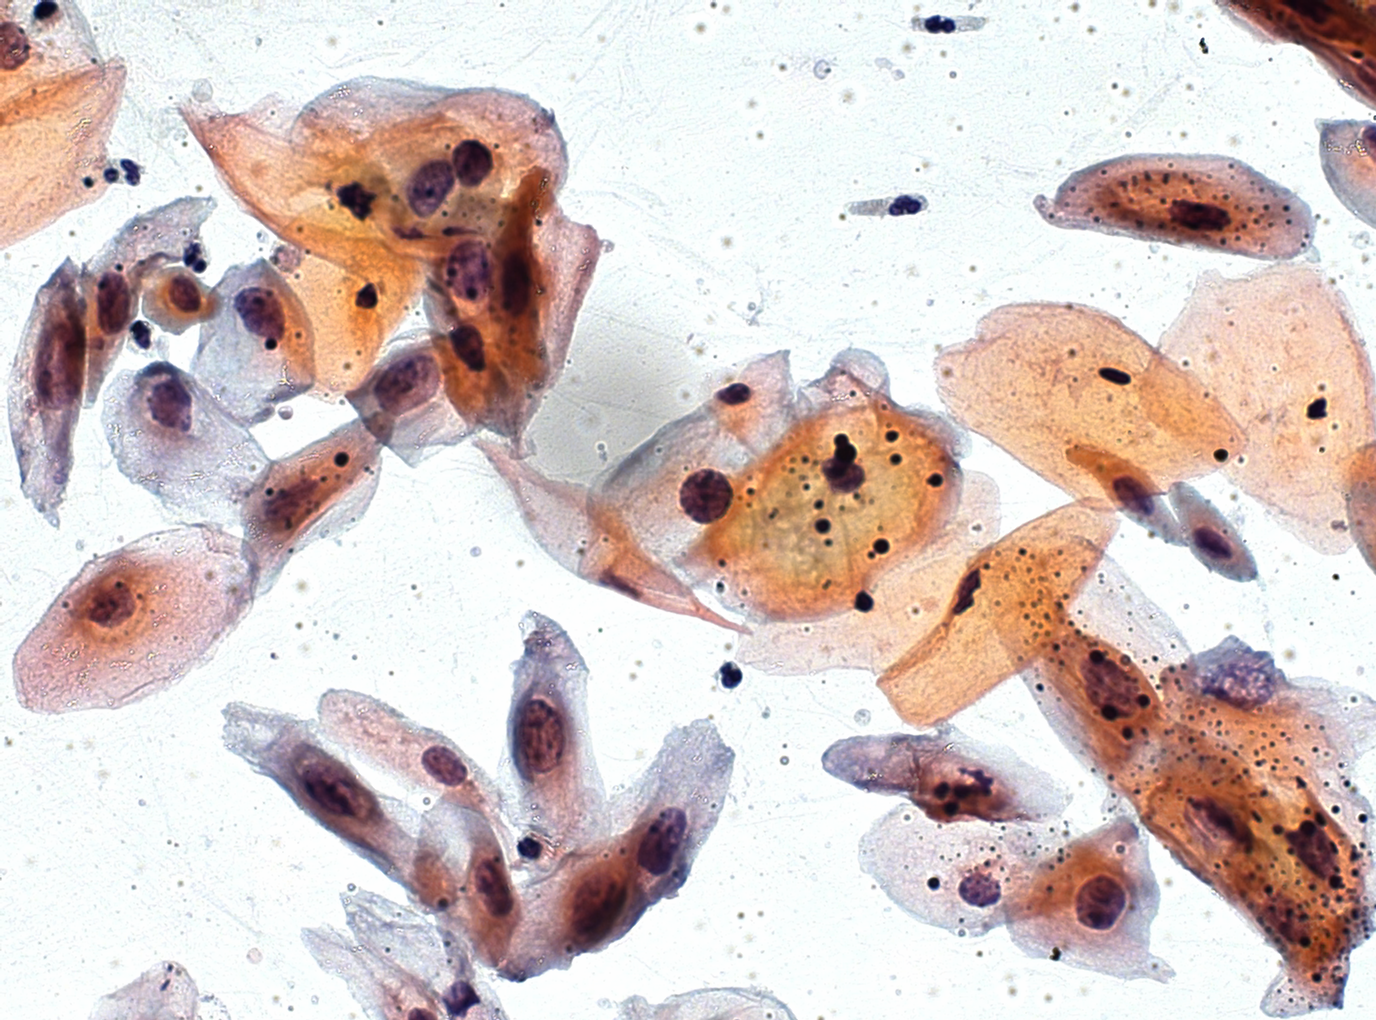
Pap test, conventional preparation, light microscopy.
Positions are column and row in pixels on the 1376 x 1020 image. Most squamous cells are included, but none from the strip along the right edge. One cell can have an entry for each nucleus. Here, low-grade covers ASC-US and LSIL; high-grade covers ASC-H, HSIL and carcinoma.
Low-grade at column 8, row 42
Low-grade at column 474, row 161
Low-grade at column 430, row 190
Low-grade at column 1198, row 211
Low-grade at column 470, row 270
Low-grade at column 518, row 277
Low-grade at column 185, row 295
NILM at column 368, row 300
Low-grade at column 113, row 301
Low-grade at column 262, row 311
Low-grade at column 469, row 341
NILM at column 1115, row 372
Low-grade at column 415, row 382
Low-grade at column 58, row 383
NILM at column 729, row 395
Low-grade at column 173, row 402
NILM at column 844, row 472
Low-grade at column 707, row 488
NILM at column 1137, row 492
Low-grade at column 294, row 500
NILM at column 1214, row 545
Low-grade at column 967, row 591
NILM at column 865, row 599
Low-grade at column 114, row 603
Low-grade at column 1244, row 682
Low-grade at column 1112, row 687
Low-grade at column 542, row 735
Low-grade at column 445, row 762
Low-grade at column 324, row 791
Low-grade at column 357, row 800
Low-grade at column 1222, row 827
Low-grade at column 667, row 840
Low-grade at column 495, row 890
NILM at column 977, row 890
Low-grade at column 1100, row 900
Low-grade at column 597, row 902
Low-grade at column 462, row 996
Most severe finding listed: atypical or low-grade squamous change (ASC-US or LSIL).